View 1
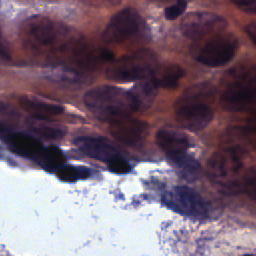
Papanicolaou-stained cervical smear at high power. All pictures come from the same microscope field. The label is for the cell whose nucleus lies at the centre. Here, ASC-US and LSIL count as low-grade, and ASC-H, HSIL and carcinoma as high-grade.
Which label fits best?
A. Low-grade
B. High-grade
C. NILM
B. High-grade
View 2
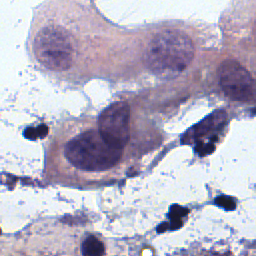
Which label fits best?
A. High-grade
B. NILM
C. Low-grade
A. High-grade